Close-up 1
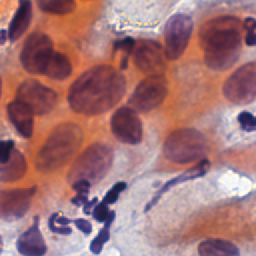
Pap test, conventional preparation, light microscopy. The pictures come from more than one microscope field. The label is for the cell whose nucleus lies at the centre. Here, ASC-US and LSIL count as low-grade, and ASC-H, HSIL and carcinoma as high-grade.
Interpretation: negative (NILM).
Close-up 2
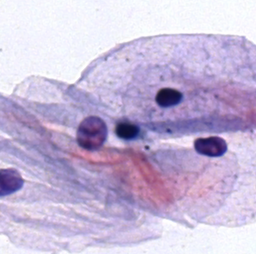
Read as negative (NILM).
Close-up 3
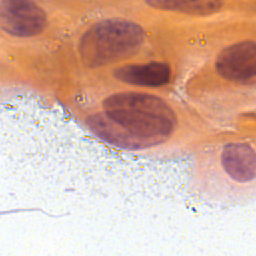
Interpretation: atypical or low-grade squamous change (ASC-US or LSIL).
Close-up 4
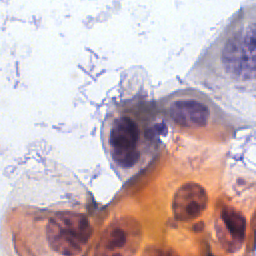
Atypical or low-grade squamous change (ASC-US or LSIL).
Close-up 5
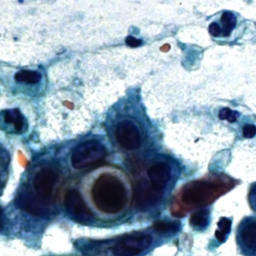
Classified as high-grade squamous abnormality (ASC-H, HSIL or carcinoma).